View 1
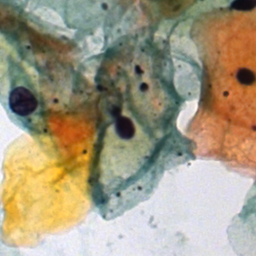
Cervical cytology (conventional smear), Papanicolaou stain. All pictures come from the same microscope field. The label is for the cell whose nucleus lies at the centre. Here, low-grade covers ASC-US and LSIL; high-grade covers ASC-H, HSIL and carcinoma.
Interpretation: negative for intraepithelial lesion or malignancy (NILM).
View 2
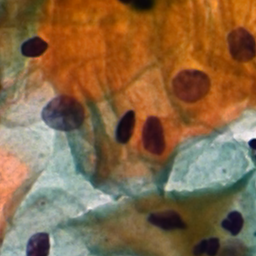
Classified as negative for intraepithelial lesion or malignancy (NILM).
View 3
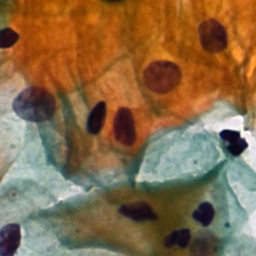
Interpretation: negative for intraepithelial lesion or malignancy (NILM).
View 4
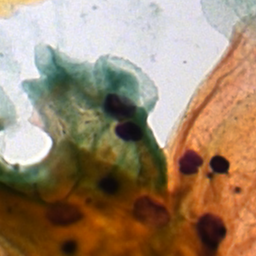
Classified as negative for intraepithelial lesion or malignancy (NILM).
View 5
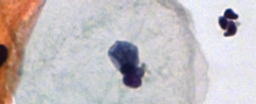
Classified as negative for intraepithelial lesion or malignancy (NILM).
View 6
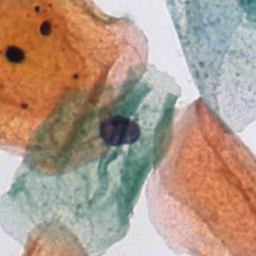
Seen here: negative for intraepithelial lesion or malignancy (NILM).
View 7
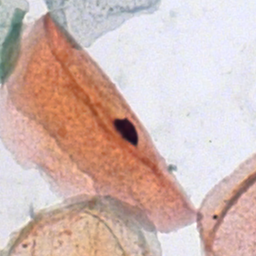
Negative for intraepithelial lesion or malignancy (NILM).
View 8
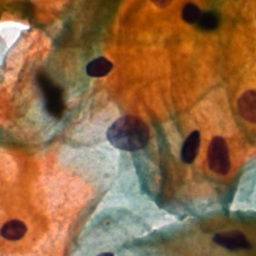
Read as negative for intraepithelial lesion or malignancy (NILM).